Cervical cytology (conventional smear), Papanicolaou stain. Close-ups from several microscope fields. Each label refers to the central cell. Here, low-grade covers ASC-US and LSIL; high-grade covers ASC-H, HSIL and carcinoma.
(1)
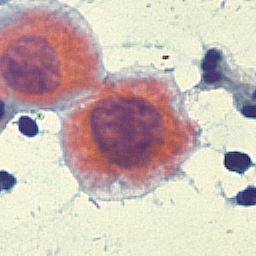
Classified as high-grade.
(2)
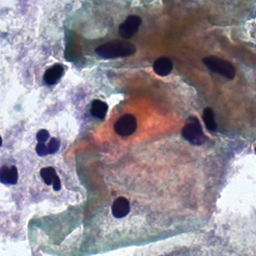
Classified as negative (NILM).
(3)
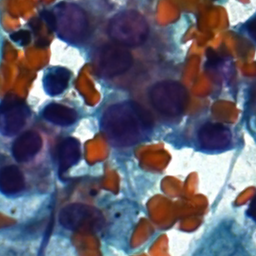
Seen here: high-grade.
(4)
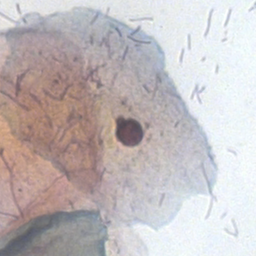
Classified as negative (NILM).
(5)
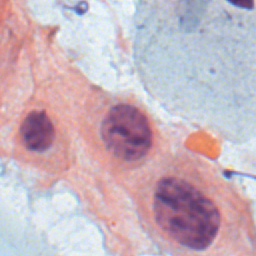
Read as atypical or low-grade squamous change (ASC-US or LSIL).
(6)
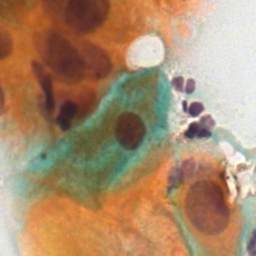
Seen here: negative (NILM).